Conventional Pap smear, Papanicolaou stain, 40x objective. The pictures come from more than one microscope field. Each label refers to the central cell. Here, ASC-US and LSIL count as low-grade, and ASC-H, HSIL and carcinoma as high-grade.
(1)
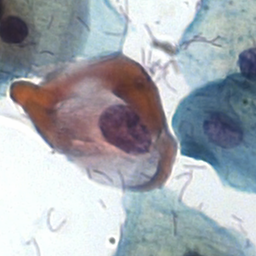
Low-grade.
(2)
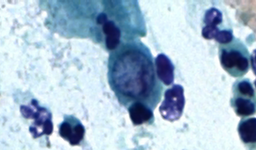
Interpretation: negative for intraepithelial lesion or malignancy (NILM).
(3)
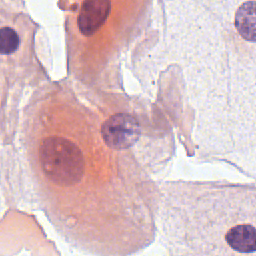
Interpretation: negative for intraepithelial lesion or malignancy (NILM).
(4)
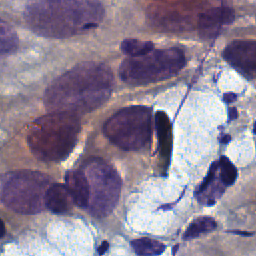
Interpretation: high-grade squamous abnormality (ASC-H, HSIL or carcinoma).
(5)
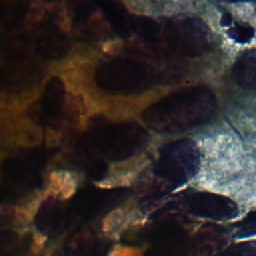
Read as high-grade squamous abnormality (ASC-H, HSIL or carcinoma).
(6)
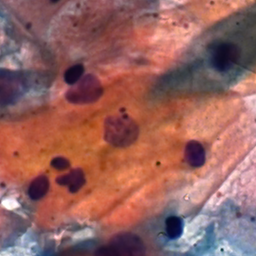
Negative for intraepithelial lesion or malignancy (NILM).
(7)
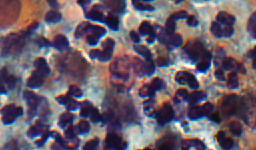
Seen here: negative for intraepithelial lesion or malignancy (NILM).
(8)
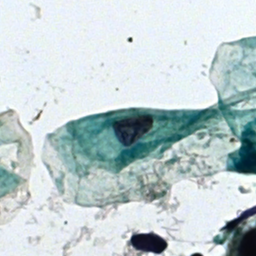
Classified as negative for intraepithelial lesion or malignancy (NILM).